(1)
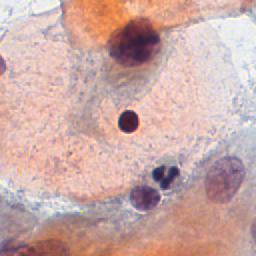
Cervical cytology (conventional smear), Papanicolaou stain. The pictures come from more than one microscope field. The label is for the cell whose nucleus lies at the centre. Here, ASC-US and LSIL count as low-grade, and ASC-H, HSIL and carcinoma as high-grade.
Negative (NILM).
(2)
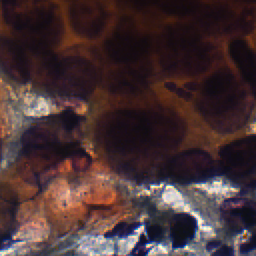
Read as high-grade.
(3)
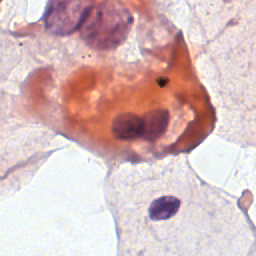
Classified as low-grade.
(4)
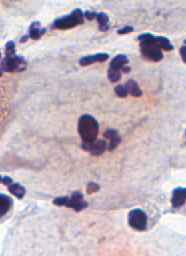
Interpretation: negative (NILM).
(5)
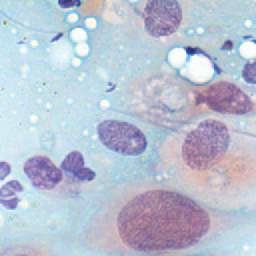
Read as negative (NILM).
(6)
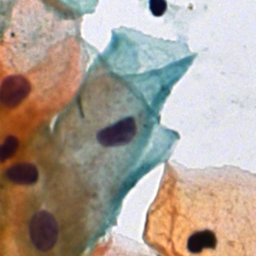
Seen here: negative (NILM).
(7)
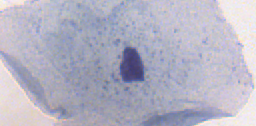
Read as negative (NILM).
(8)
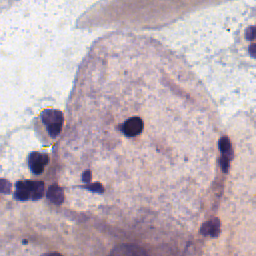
Classified as negative (NILM).